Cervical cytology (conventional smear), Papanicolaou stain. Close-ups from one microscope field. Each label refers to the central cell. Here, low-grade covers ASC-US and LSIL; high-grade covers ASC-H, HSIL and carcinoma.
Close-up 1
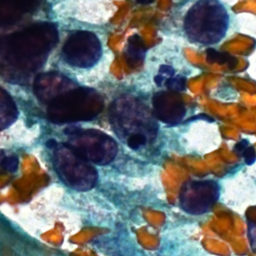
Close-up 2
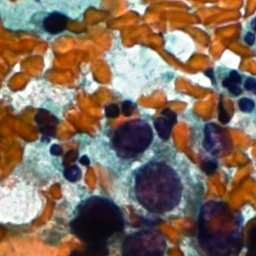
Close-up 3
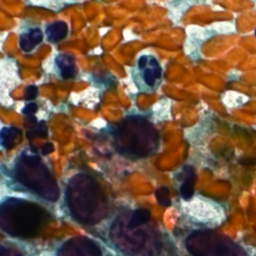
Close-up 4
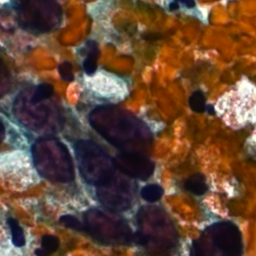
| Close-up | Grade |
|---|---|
| 1 | high-grade range, ASC-H to squamous cell carcinoma |
| 2 | high-grade range, ASC-H to squamous cell carcinoma |
| 3 | high-grade range, ASC-H to squamous cell carcinoma |
| 4 | high-grade range, ASC-H to squamous cell carcinoma |